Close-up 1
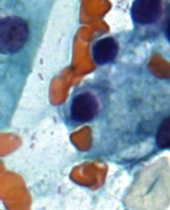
Pap test, conventional preparation, light microscopy.
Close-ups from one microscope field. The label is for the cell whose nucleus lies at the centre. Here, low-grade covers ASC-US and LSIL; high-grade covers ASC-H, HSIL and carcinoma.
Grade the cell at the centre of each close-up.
Read as negative (NILM).
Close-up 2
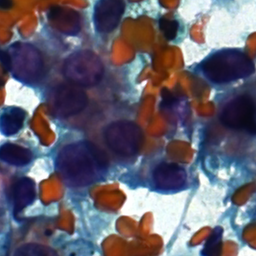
Interpretation: high-grade (ASC-H or worse).
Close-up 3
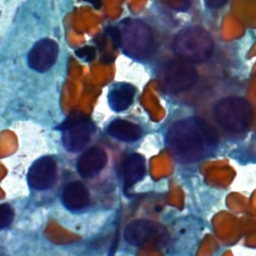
Interpretation: negative (NILM).
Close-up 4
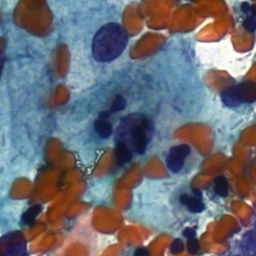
Interpretation: negative (NILM).
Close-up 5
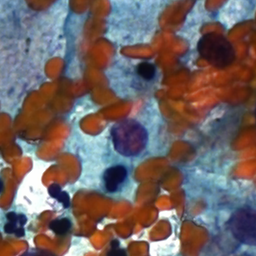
Read as negative (NILM).
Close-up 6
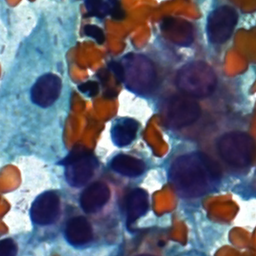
Interpretation: negative (NILM).
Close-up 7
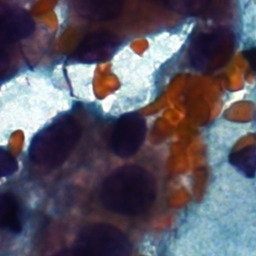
Read as high-grade (ASC-H or worse).
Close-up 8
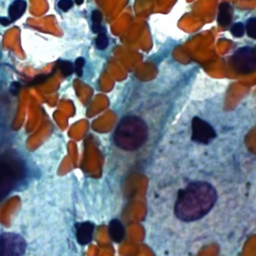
Seen here: negative (NILM).